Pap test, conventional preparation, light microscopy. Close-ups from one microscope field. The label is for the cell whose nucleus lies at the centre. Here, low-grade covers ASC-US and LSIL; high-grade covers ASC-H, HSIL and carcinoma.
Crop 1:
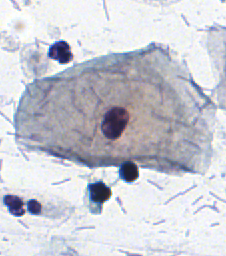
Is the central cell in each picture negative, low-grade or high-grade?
Negative for intraepithelial lesion or malignancy (NILM).
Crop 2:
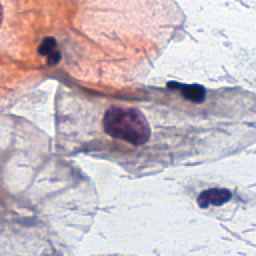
Seen here: negative for intraepithelial lesion or malignancy (NILM).
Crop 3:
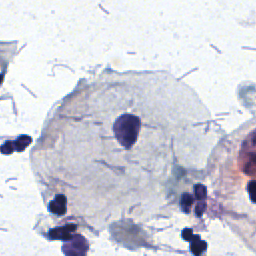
Read as negative for intraepithelial lesion or malignancy (NILM).